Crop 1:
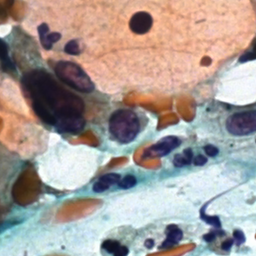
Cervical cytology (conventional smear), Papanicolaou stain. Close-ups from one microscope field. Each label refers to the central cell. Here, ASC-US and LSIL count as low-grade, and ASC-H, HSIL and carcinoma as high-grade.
Read as NILM.
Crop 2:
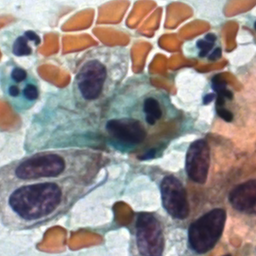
Interpretation: NILM.
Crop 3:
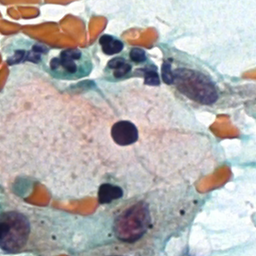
Read as NILM.
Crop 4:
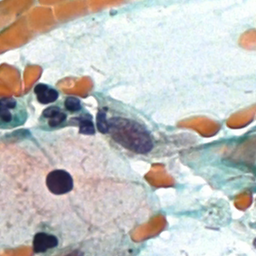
Read as high-grade (ASC-H or worse).
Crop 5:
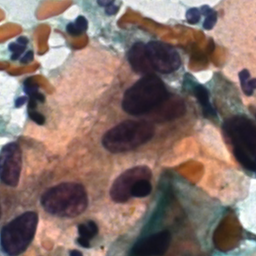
Seen here: high-grade (ASC-H or worse).
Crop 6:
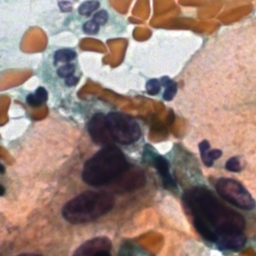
Classified as high-grade (ASC-H or worse).
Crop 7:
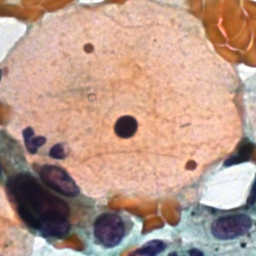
NILM.
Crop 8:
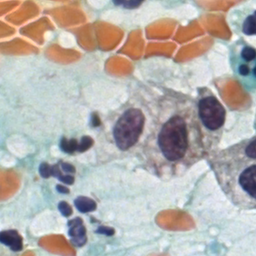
High-grade (ASC-H or worse).